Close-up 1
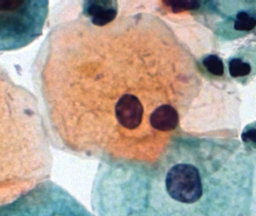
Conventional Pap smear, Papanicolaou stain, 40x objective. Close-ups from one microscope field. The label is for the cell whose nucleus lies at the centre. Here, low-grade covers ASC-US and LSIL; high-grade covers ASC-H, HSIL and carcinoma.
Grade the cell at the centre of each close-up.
Read as NILM.
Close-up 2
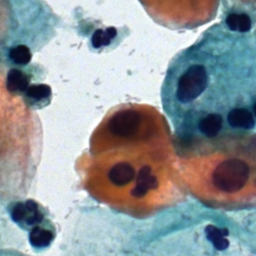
Read as NILM.
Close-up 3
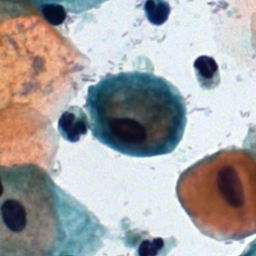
Classified as NILM.
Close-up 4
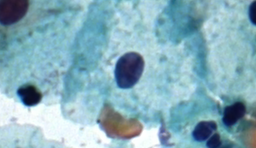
Read as NILM.
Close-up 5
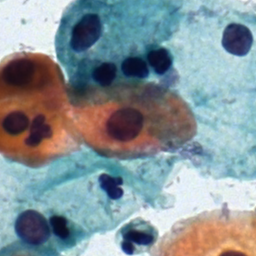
Read as NILM.
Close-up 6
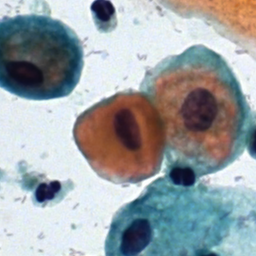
Classified as NILM.
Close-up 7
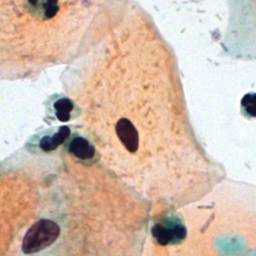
Read as NILM.
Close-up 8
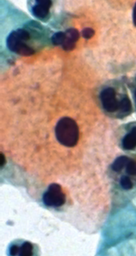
Seen here: NILM.